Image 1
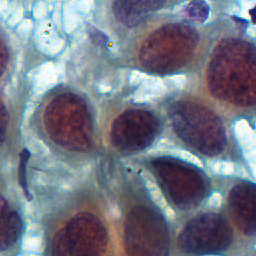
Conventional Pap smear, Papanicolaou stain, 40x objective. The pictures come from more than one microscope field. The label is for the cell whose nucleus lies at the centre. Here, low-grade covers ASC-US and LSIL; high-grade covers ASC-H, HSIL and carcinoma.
Grade: high-grade (ASC-H or worse)
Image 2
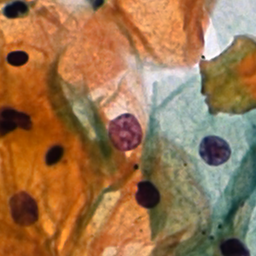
Grade: NILM